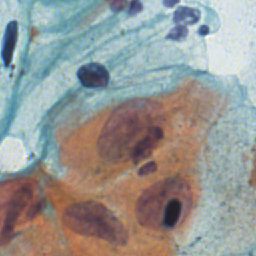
Conventional Pap smear, Papanicolaou stain, 40x objective.
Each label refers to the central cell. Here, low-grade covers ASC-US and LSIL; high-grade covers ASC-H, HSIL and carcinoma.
Seen here: low-grade range, ASC-US to LSIL.